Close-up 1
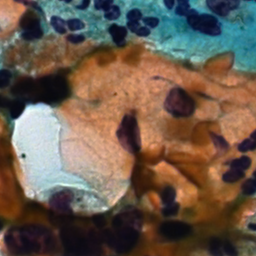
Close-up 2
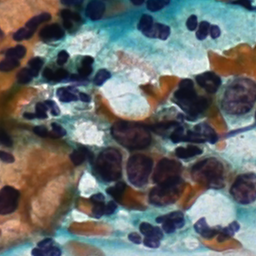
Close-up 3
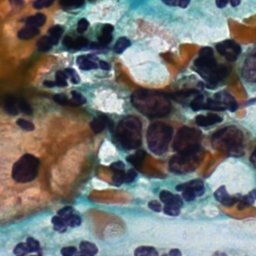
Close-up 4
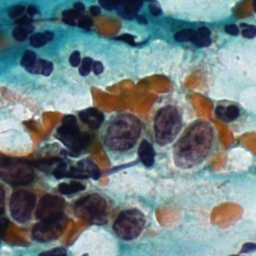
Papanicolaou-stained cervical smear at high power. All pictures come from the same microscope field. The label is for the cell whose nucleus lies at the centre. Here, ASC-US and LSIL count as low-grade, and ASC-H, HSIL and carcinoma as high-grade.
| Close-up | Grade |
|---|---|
| 1 | negative for intraepithelial lesion or malignancy (NILM) |
| 2 | high-grade squamous abnormality (ASC-H, HSIL or carcinoma) |
| 3 | high-grade squamous abnormality (ASC-H, HSIL or carcinoma) |
| 4 | high-grade squamous abnormality (ASC-H, HSIL or carcinoma) |